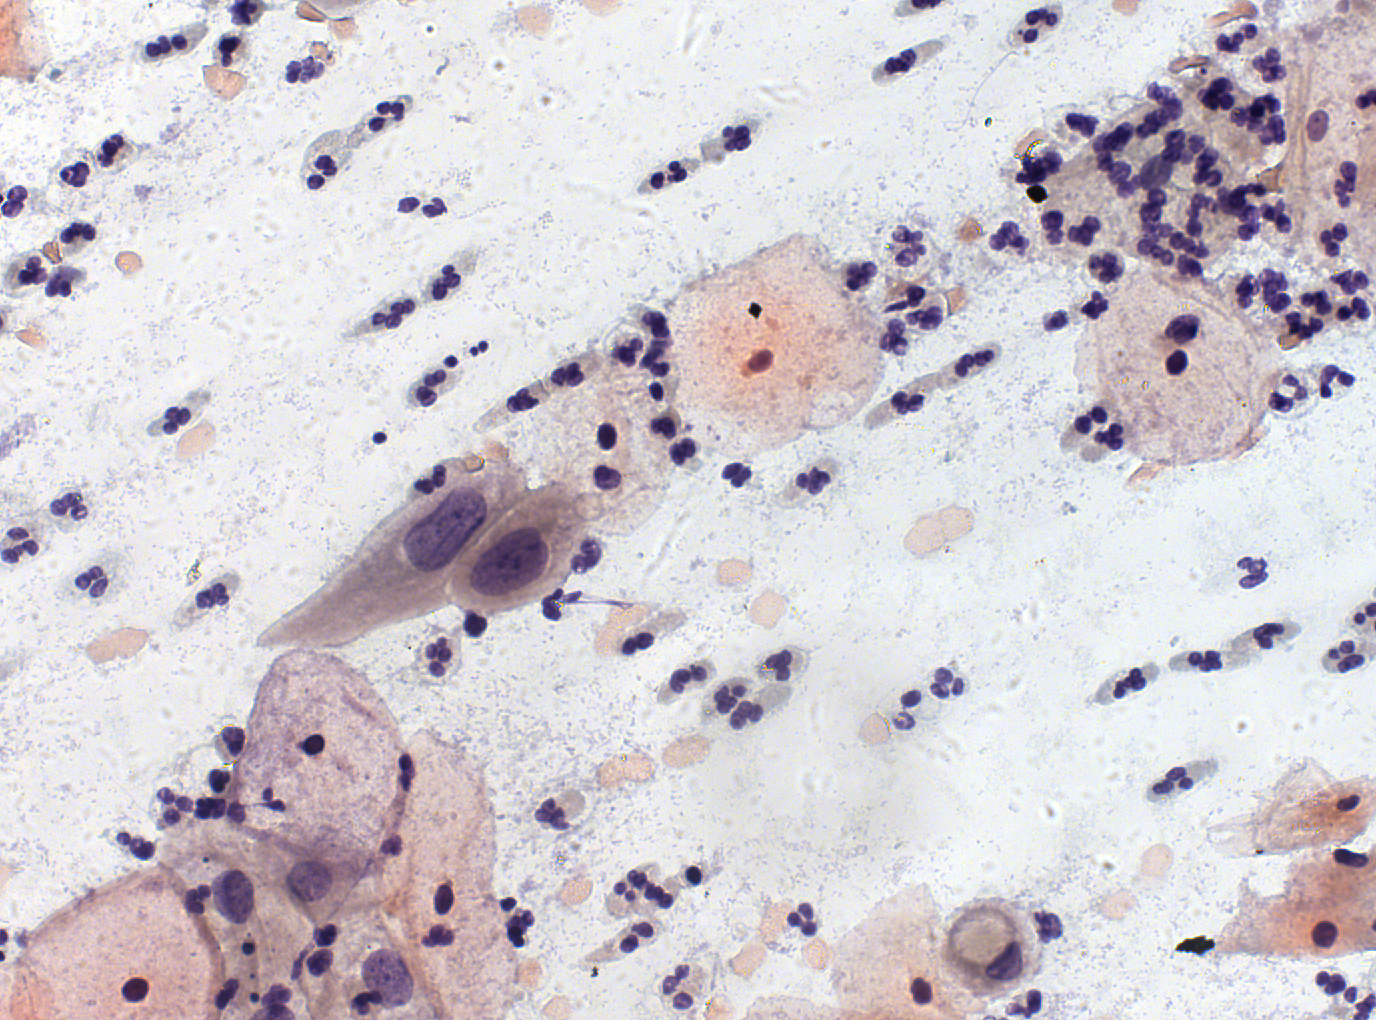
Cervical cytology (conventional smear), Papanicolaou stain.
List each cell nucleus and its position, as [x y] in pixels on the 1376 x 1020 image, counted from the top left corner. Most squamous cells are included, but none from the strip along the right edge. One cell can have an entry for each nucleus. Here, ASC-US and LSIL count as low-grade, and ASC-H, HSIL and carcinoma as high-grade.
Low-grade range, ASC-US to LSIL: [444 540]; [507 565]; [235 886]; [307 887]; [380 984]
Negative (NILM): [1184 362]; [758 363]; [613 430]; [309 746]; [443 899]; [1018 952]; [134 980]; [919 987]
Most severe finding listed: low-grade (ASC-US or LSIL).